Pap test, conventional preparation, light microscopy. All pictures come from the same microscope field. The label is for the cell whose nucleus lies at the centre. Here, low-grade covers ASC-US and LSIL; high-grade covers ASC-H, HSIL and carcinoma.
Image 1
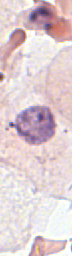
Read as NILM.
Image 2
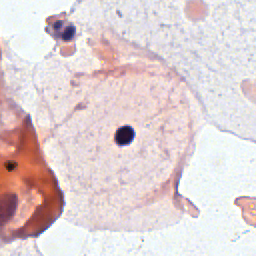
Interpretation: NILM.
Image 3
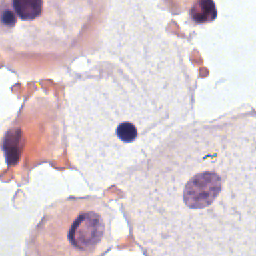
NILM.
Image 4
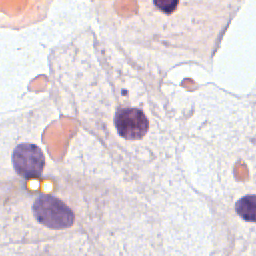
Read as NILM.
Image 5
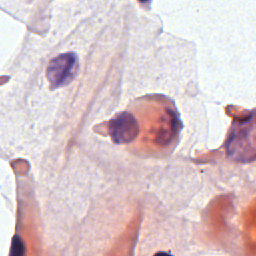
NILM.